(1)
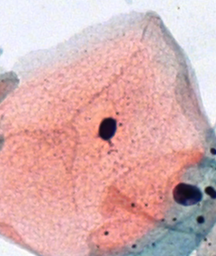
Cervical cytology (conventional smear), Papanicolaou stain.
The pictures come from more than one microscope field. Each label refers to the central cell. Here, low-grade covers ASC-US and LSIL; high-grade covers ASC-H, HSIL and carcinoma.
Seen here: negative (NILM).
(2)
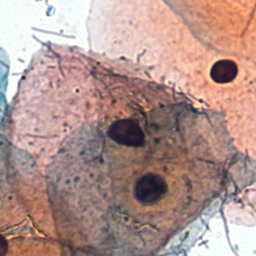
Read as negative (NILM).
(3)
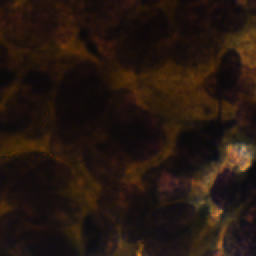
Classified as high-grade.
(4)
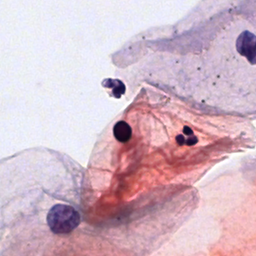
Seen here: negative (NILM).
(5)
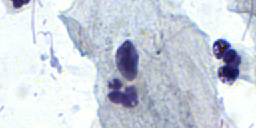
Negative (NILM).